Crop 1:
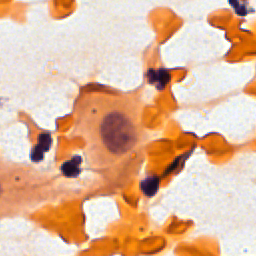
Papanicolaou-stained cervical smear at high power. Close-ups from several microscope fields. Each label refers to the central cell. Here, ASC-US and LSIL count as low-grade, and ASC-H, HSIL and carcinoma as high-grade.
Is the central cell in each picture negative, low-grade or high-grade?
Classified as NILM.
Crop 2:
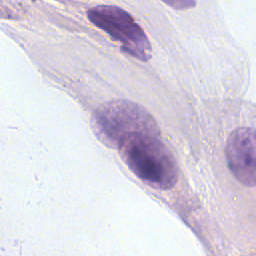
Read as low-grade.
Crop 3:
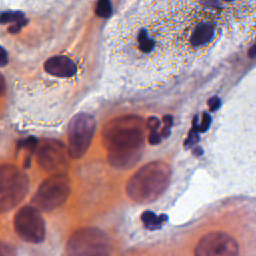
Classified as NILM.
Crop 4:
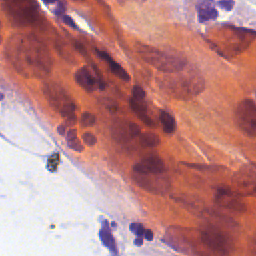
Classified as low-grade.